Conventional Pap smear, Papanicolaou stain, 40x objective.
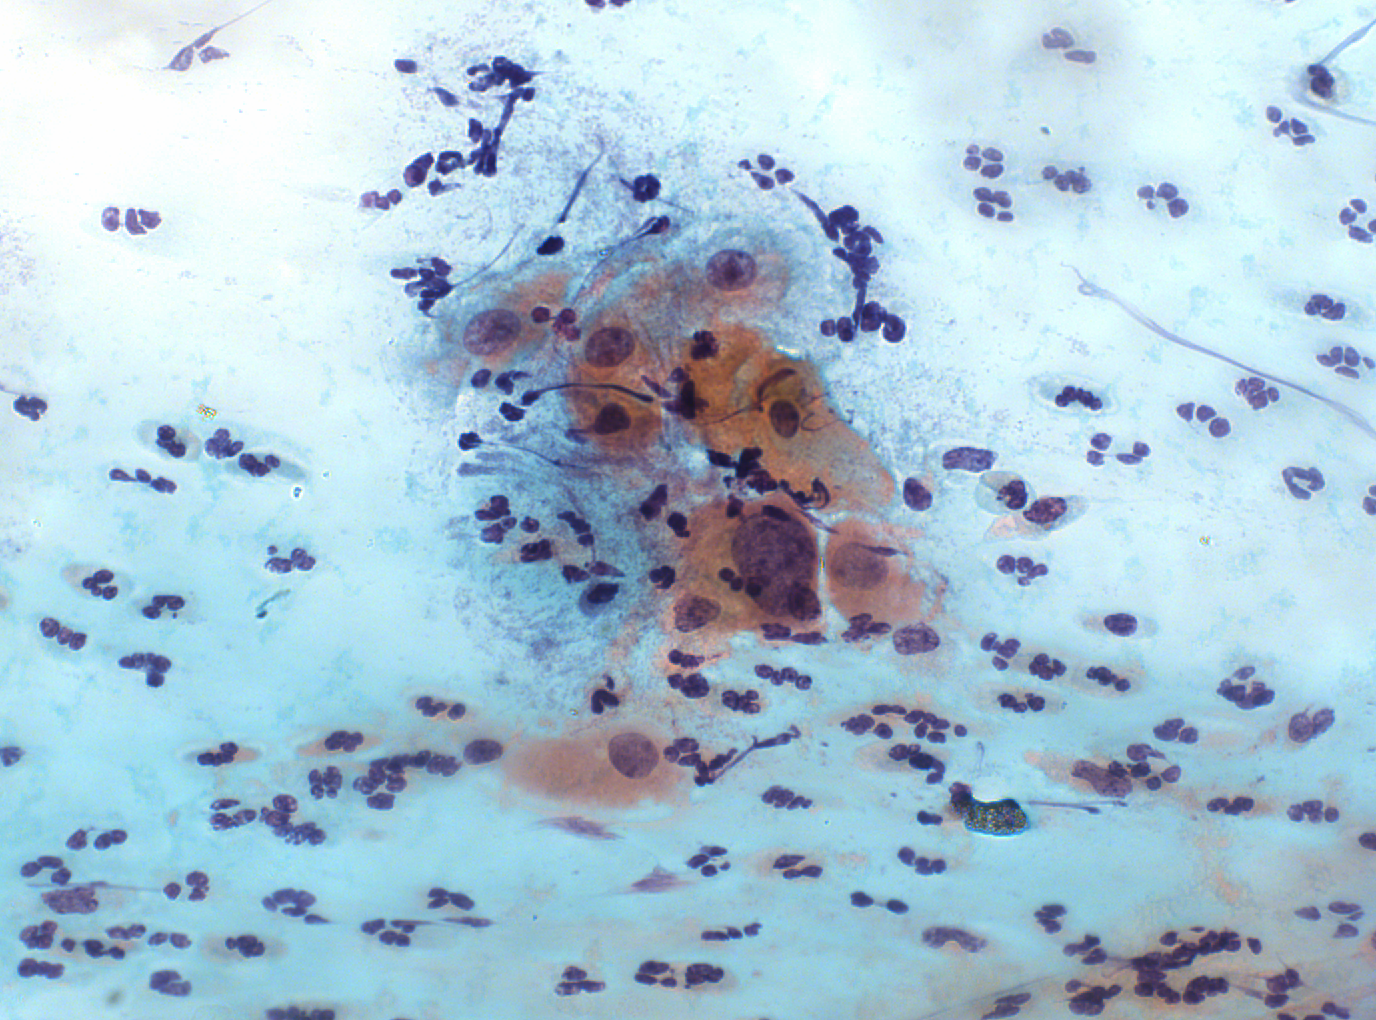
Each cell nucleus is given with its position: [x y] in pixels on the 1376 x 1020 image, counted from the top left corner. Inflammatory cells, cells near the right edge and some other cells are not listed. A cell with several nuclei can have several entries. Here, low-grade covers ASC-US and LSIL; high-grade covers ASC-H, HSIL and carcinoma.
1. NILM: [724 276]
2. NILM: [492 320]
3. NILM: [614 340]
4. NILM: [619 413]
5. NILM: [772 415]
6. NILM: [859 558]
7. Low-grade: [779 559]
8. NILM: [687 622]
9. NILM: [905 638]
10. NILM: [644 753]
Most severe finding listed: low-grade range, ASC-US to LSIL.